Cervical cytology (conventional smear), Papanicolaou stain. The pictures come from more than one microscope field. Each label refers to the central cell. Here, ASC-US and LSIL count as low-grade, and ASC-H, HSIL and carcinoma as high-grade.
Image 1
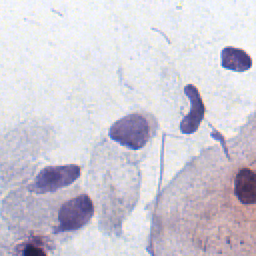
Read as negative for intraepithelial lesion or malignancy (NILM).
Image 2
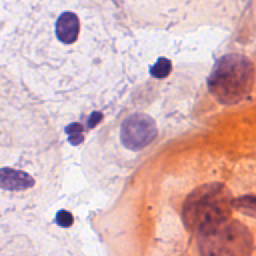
Seen here: negative for intraepithelial lesion or malignancy (NILM).
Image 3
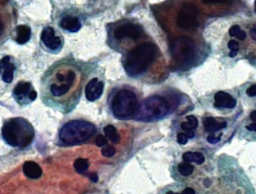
Seen here: high-grade.
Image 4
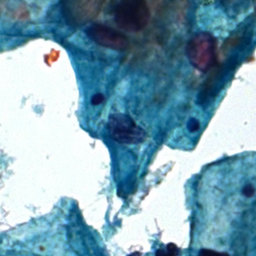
Classified as negative for intraepithelial lesion or malignancy (NILM).
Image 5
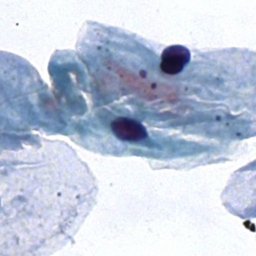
Read as negative for intraepithelial lesion or malignancy (NILM).